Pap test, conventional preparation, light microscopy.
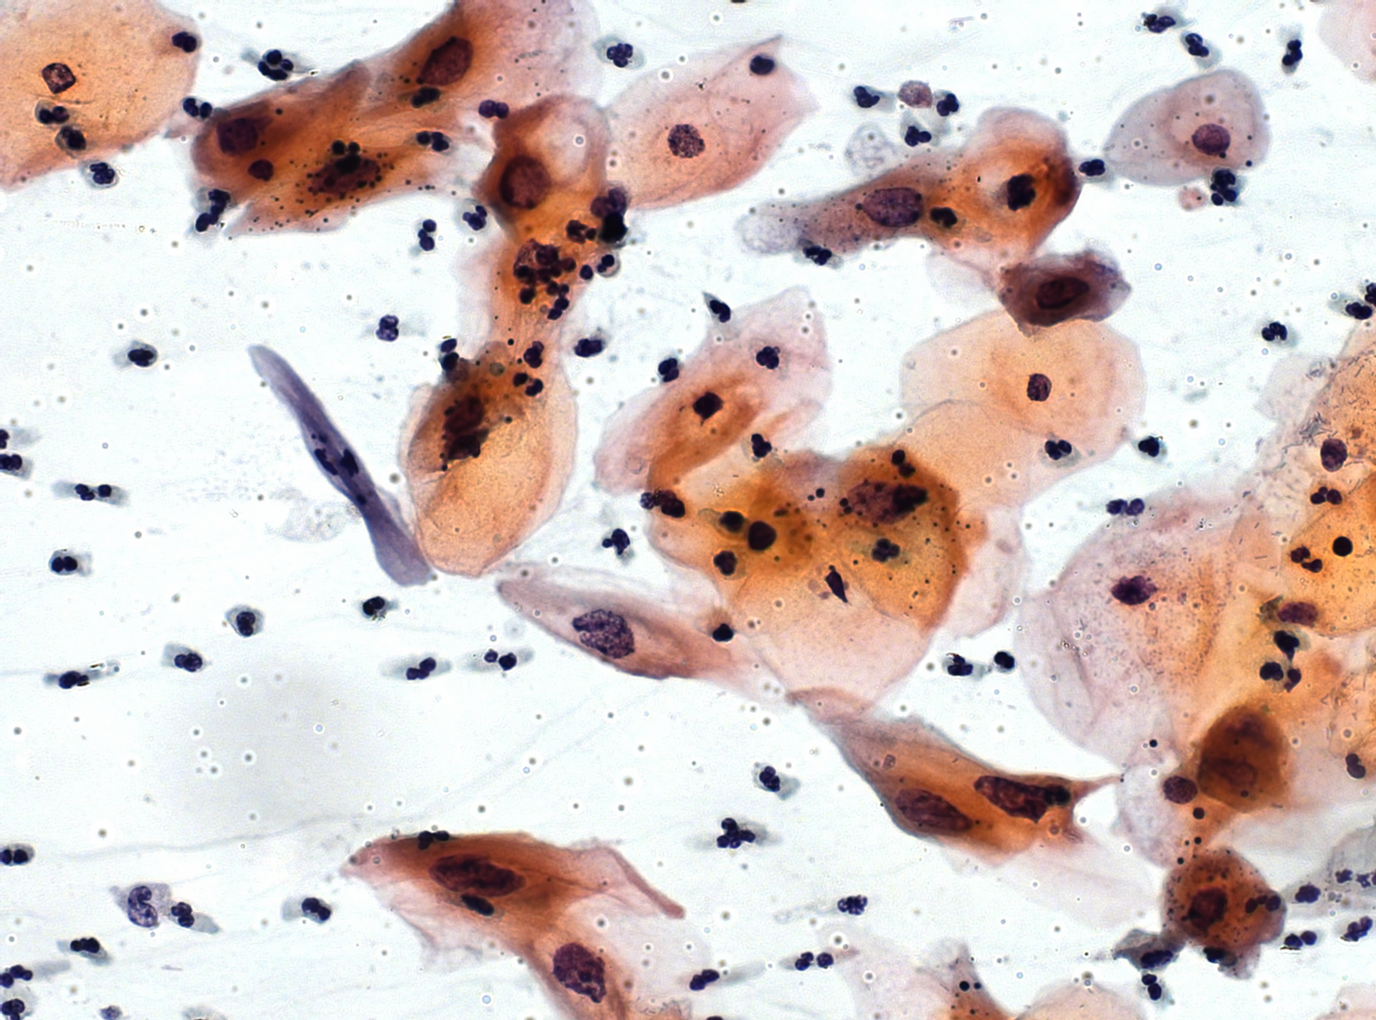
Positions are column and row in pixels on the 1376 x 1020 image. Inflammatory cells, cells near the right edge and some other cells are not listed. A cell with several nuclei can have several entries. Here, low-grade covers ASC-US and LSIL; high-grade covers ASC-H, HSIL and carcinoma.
1. Low-grade: column 449, row 61
2. Low-grade: column 62, row 78
3. Low-grade: column 238, row 132
4. NILM: column 1217, row 144
5. NILM: column 693, row 147
6. Low-grade: column 347, row 176
7. Low-grade: column 525, row 183
8. Low-grade: column 898, row 200
9. Low-grade: column 538, row 267
10. Low-grade: column 1065, row 290
11. NILM: column 1042, row 388
12. NILM: column 707, row 407
13. Low-grade: column 464, row 415
14. Low-grade: column 880, row 498
15. NILM: column 768, row 536
16. Low-grade: column 604, row 628
17. NILM: column 1239, row 775
18. Low-grade: column 1010, row 793
19. NILM: column 1183, row 794
20. Low-grade: column 933, row 812
21. Low-grade: column 455, row 868
22. Low-grade: column 498, row 878
23. NILM: column 1219, row 904
24. Low-grade: column 583, row 972
Most severe finding listed: low-grade range, ASC-US to LSIL.